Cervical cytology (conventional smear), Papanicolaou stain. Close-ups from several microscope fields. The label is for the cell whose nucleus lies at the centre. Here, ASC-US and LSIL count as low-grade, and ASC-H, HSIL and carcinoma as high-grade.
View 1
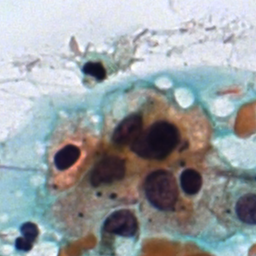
Read as high-grade.
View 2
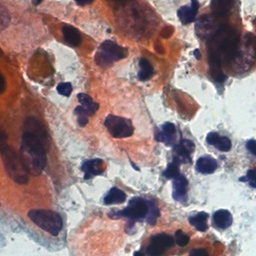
Classified as low-grade (ASC-US or LSIL).
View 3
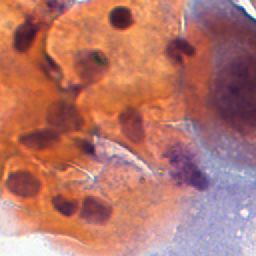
Seen here: negative for intraepithelial lesion or malignancy (NILM).
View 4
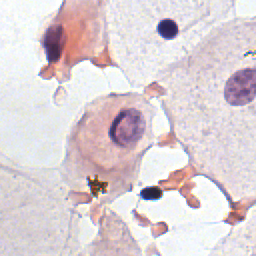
Read as low-grade (ASC-US or LSIL).
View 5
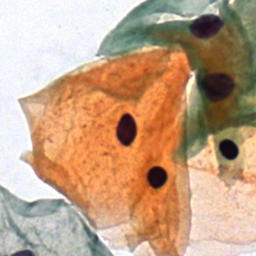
Negative for intraepithelial lesion or malignancy (NILM).